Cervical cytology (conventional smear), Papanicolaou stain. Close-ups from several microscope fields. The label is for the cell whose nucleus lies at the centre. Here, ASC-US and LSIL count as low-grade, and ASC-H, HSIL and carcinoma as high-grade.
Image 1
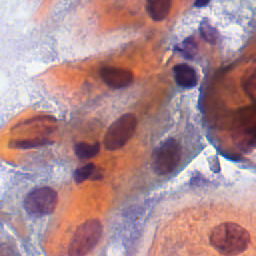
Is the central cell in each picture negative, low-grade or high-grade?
Classified as negative for intraepithelial lesion or malignancy (NILM).
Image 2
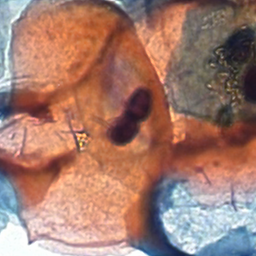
Read as low-grade.